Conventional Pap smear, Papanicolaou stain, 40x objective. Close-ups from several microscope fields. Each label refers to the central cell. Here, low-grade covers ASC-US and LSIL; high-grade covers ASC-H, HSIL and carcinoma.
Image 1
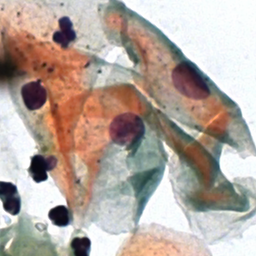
Negative (NILM).
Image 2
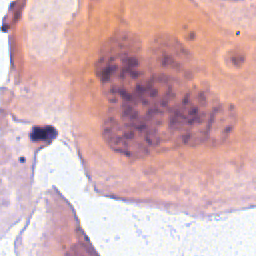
Interpretation: low-grade (ASC-US or LSIL).
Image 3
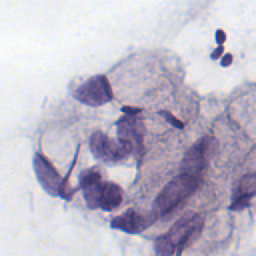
Negative (NILM).
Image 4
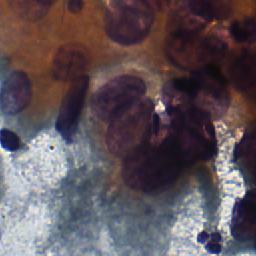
Seen here: high-grade squamous abnormality (ASC-H, HSIL or carcinoma).
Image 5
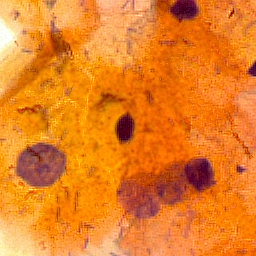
Classified as negative (NILM).
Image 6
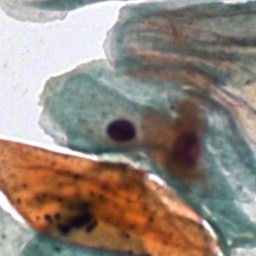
Seen here: negative (NILM).